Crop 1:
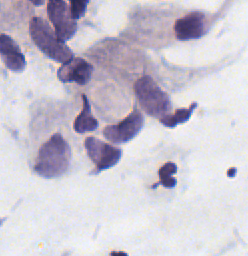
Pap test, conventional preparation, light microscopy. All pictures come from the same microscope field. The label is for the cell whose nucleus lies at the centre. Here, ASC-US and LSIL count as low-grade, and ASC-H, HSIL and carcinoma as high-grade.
Negative for intraepithelial lesion or malignancy (NILM).
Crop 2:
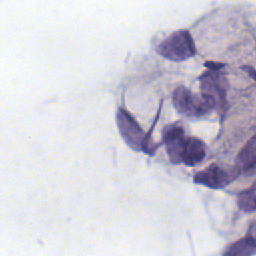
Seen here: negative for intraepithelial lesion or malignancy (NILM).